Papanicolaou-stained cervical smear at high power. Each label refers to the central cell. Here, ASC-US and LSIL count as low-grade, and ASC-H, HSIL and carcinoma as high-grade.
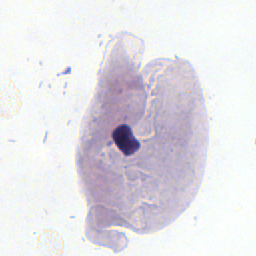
Grade: NILM